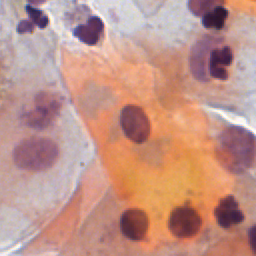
Papanicolaou-stained cervical smear at high power.
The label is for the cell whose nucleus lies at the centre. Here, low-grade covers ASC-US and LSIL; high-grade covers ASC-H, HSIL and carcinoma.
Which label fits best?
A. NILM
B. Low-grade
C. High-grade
A. NILM